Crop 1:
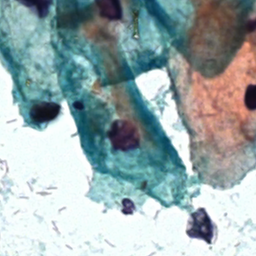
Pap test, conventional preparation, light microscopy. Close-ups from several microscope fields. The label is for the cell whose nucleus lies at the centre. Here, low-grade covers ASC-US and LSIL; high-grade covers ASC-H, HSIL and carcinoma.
Interpretation: negative (NILM).
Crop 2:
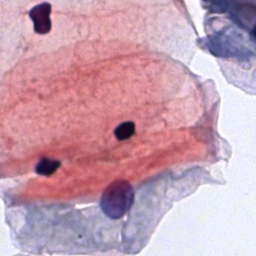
Read as negative (NILM).